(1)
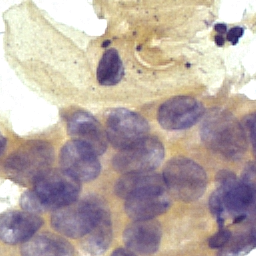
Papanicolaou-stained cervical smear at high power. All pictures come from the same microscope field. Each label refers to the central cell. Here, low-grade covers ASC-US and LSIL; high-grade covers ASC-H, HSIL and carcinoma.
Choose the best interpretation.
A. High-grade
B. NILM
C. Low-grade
B. NILM
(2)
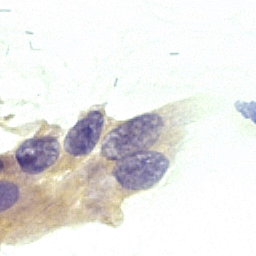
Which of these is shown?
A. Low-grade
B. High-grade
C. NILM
C. NILM